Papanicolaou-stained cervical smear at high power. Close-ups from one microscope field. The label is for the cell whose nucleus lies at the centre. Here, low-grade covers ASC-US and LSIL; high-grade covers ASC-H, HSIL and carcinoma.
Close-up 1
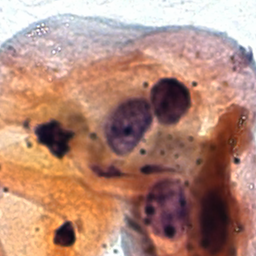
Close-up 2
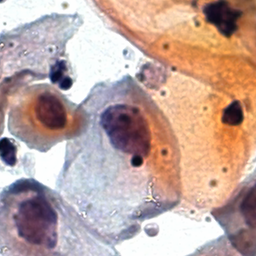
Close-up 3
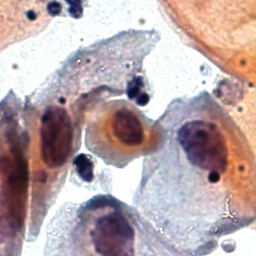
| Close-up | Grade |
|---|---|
| 1 | atypical or low-grade squamous change (ASC-US or LSIL) |
| 2 | atypical or low-grade squamous change (ASC-US or LSIL) |
| 3 | atypical or low-grade squamous change (ASC-US or LSIL) |